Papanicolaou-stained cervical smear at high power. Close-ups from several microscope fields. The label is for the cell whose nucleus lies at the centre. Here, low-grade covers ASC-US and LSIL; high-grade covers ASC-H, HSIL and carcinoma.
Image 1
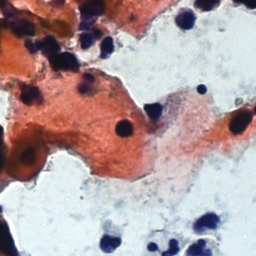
Negative (NILM).
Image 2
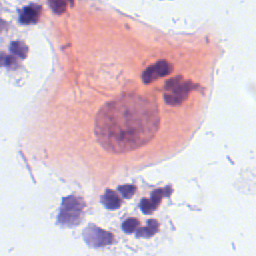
Classified as low-grade range, ASC-US to LSIL.
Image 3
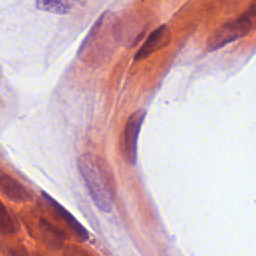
Read as low-grade range, ASC-US to LSIL.
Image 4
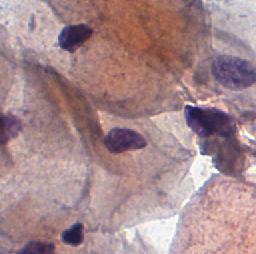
Classified as negative (NILM).
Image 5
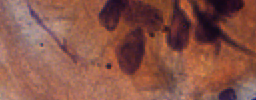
Interpretation: negative (NILM).
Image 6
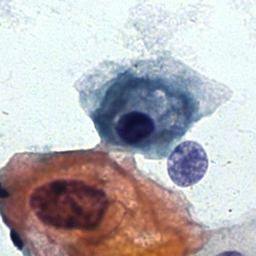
Interpretation: low-grade range, ASC-US to LSIL.